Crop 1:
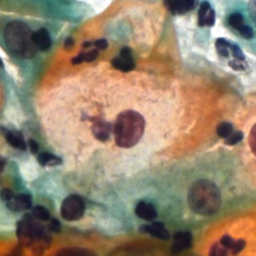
Cervical cytology (conventional smear), Papanicolaou stain.
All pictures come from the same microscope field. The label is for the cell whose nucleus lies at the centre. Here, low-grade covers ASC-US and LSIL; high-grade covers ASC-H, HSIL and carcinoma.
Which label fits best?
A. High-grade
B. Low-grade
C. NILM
C. NILM
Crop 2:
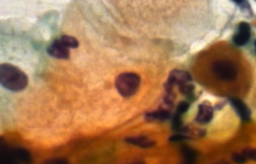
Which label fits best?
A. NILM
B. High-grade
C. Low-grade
A. NILM